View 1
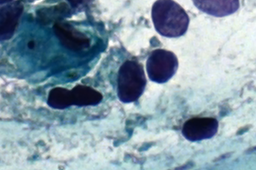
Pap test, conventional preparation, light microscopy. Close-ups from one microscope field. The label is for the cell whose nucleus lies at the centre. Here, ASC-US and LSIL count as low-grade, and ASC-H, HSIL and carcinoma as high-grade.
Grade: high-grade squamous abnormality (ASC-H, HSIL or carcinoma)
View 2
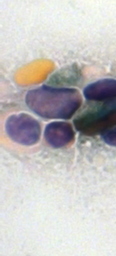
Grade: high-grade squamous abnormality (ASC-H, HSIL or carcinoma)
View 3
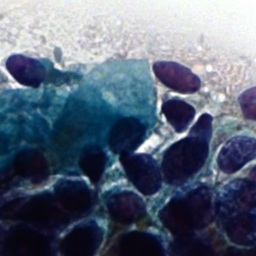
Grade: high-grade squamous abnormality (ASC-H, HSIL or carcinoma)